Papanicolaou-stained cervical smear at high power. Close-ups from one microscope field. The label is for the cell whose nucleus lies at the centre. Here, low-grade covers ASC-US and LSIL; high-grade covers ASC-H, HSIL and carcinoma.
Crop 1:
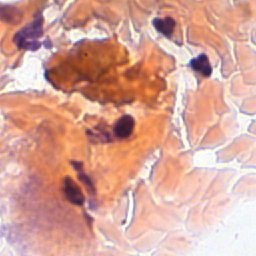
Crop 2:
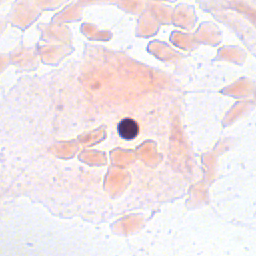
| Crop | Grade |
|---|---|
| 1 | NILM |
| 2 | NILM |